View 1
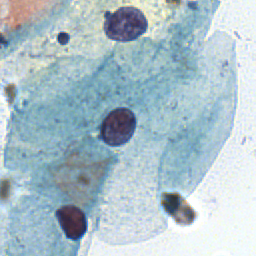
Pap test, conventional preparation, light microscopy.
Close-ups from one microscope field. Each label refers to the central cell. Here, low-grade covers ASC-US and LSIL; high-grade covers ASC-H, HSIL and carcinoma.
{"grade": "NILM"}
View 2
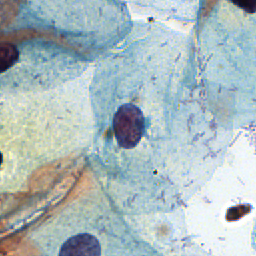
{"grade": "NILM"}
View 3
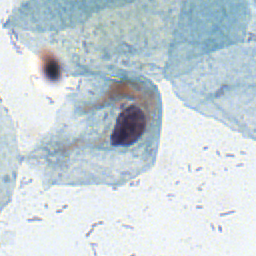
{"grade": "NILM"}